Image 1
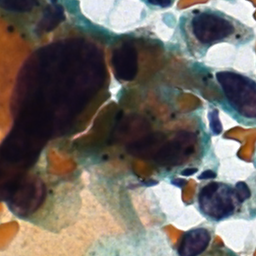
Cervical cytology (conventional smear), Papanicolaou stain.
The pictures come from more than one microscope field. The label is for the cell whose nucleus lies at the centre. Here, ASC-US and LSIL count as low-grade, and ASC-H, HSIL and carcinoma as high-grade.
Seen here: high-grade (ASC-H or worse).
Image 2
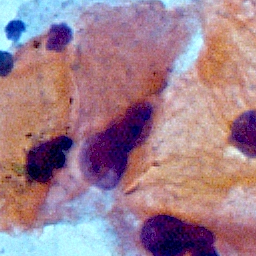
Low-grade (ASC-US or LSIL).
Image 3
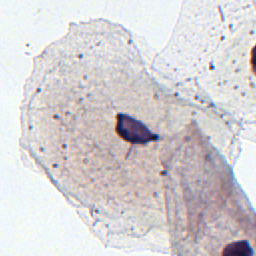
Classified as negative for intraepithelial lesion or malignancy (NILM).
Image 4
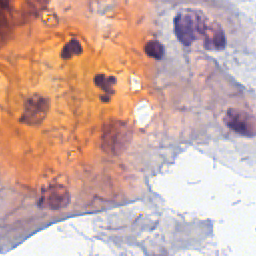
Seen here: negative for intraepithelial lesion or malignancy (NILM).
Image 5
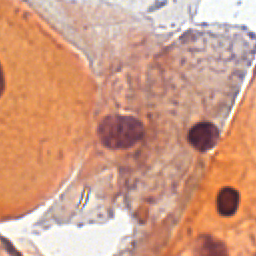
Negative for intraepithelial lesion or malignancy (NILM).